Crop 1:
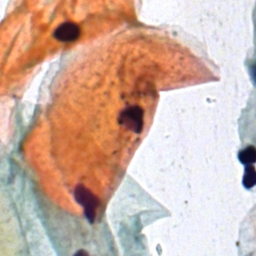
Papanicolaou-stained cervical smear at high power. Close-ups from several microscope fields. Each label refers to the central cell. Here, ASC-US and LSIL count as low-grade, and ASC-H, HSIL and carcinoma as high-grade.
Interpretation: negative (NILM).
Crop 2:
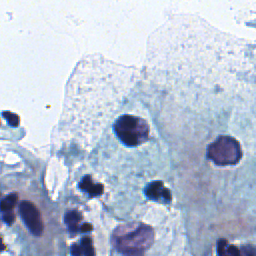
Read as negative (NILM).
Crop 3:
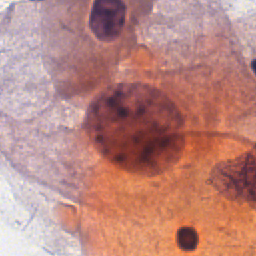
Read as low-grade range, ASC-US to LSIL.
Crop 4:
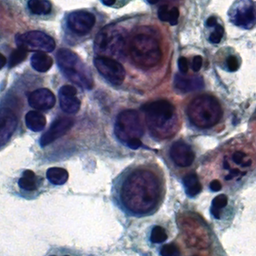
High-grade squamous abnormality (ASC-H, HSIL or carcinoma).
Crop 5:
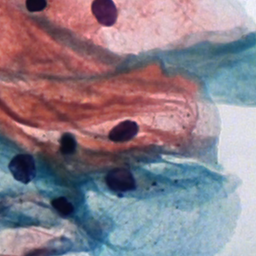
Interpretation: negative (NILM).